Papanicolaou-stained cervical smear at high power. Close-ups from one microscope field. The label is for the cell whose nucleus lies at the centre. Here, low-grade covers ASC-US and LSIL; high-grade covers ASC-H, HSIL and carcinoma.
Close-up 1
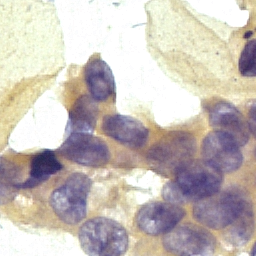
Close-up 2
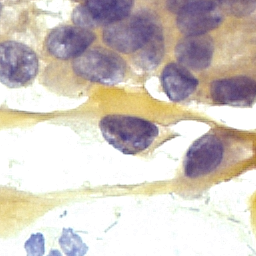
Close-up 1: NILM
Close-up 2: low-grade range, ASC-US to LSIL